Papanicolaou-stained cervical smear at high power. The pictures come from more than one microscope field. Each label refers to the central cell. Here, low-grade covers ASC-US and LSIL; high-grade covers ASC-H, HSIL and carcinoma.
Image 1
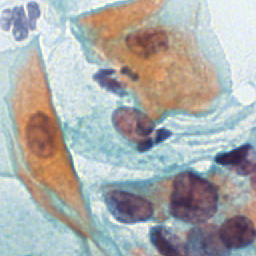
Grade: negative for intraepithelial lesion or malignancy (NILM)
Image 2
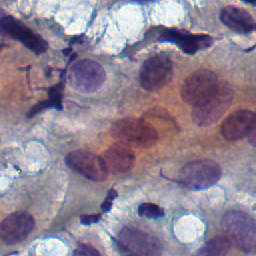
Grade: negative for intraepithelial lesion or malignancy (NILM)
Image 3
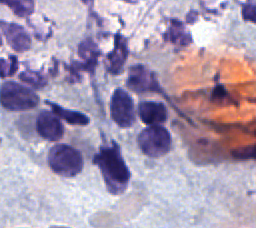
Grade: negative for intraepithelial lesion or malignancy (NILM)
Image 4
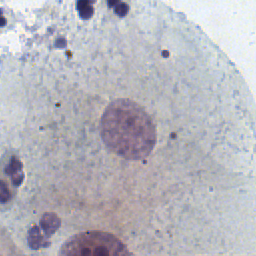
Grade: low-grade (ASC-US or LSIL)